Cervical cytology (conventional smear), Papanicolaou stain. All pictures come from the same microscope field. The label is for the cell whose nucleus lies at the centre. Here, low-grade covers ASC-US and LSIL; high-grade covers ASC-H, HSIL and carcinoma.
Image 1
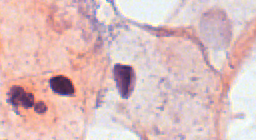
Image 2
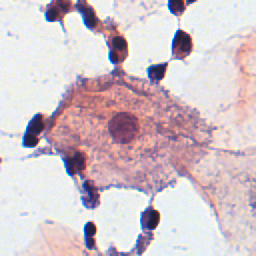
Image 1: negative (NILM)
Image 2: negative (NILM)